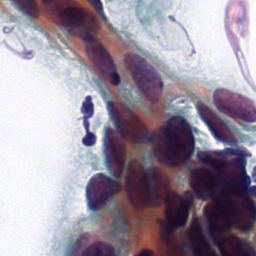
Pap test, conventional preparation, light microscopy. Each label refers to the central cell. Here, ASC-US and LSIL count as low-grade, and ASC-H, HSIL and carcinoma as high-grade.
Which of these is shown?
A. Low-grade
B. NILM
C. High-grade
C. High-grade